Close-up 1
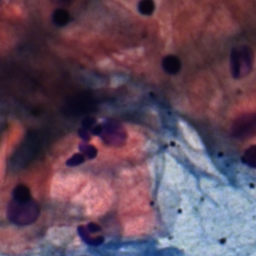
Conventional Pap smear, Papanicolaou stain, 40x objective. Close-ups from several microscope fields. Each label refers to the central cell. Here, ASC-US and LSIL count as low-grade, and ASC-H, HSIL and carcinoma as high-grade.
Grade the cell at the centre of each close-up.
Negative for intraepithelial lesion or malignancy (NILM).
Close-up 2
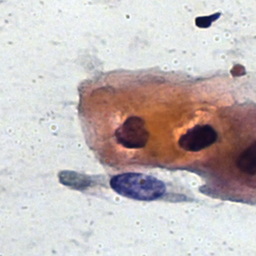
Classified as low-grade (ASC-US or LSIL).
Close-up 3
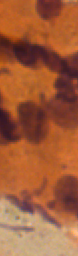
Seen here: negative for intraepithelial lesion or malignancy (NILM).
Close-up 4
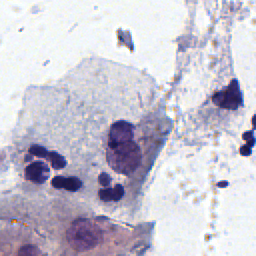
Negative for intraepithelial lesion or malignancy (NILM).
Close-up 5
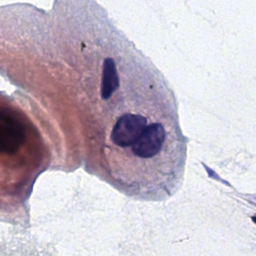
Read as low-grade (ASC-US or LSIL).
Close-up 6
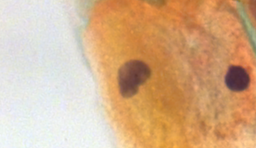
Interpretation: negative for intraepithelial lesion or malignancy (NILM).
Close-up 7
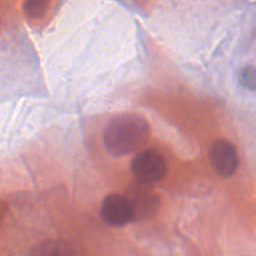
Negative for intraepithelial lesion or malignancy (NILM).
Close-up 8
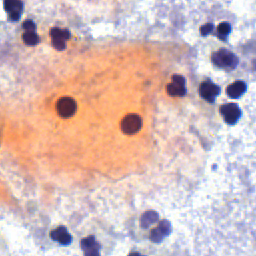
Negative for intraepithelial lesion or malignancy (NILM).